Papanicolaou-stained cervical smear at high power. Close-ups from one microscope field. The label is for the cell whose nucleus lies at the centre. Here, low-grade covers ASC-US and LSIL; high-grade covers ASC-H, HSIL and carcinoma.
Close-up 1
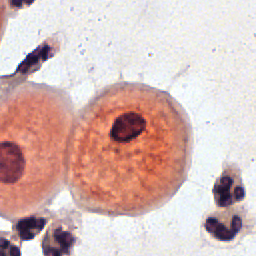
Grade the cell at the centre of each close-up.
Read as negative for intraepithelial lesion or malignancy (NILM).
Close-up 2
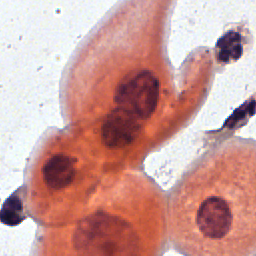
Seen here: low-grade (ASC-US or LSIL).
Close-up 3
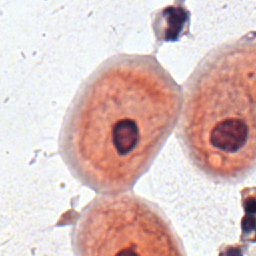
Classified as negative for intraepithelial lesion or malignancy (NILM).
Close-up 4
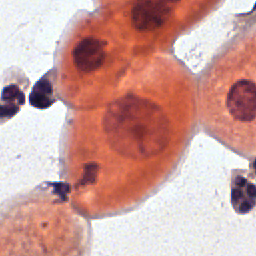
Classified as low-grade (ASC-US or LSIL).
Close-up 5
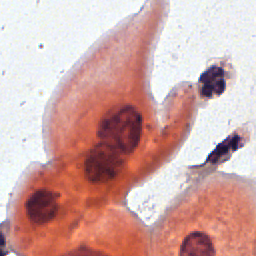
Classified as low-grade (ASC-US or LSIL).
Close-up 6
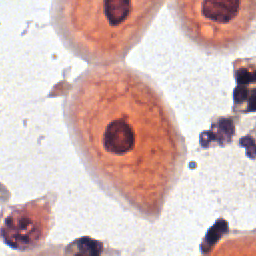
Classified as negative for intraepithelial lesion or malignancy (NILM).